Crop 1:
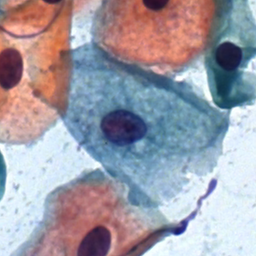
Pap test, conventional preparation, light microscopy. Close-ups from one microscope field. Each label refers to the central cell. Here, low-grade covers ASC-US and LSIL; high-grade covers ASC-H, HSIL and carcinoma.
{"grade": "NILM"}
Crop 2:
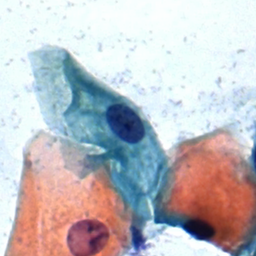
{"grade": "NILM"}
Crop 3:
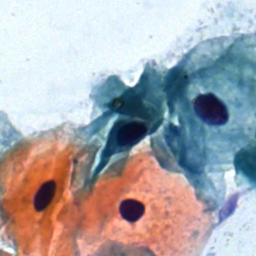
{"grade": "NILM"}
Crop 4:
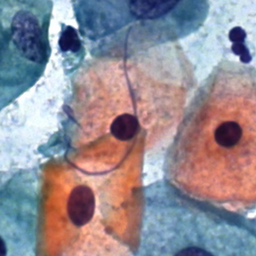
{"grade": "NILM"}
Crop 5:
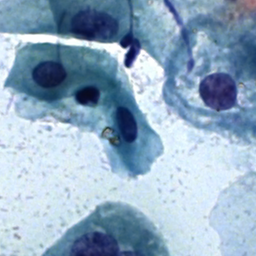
{"grade": "NILM"}
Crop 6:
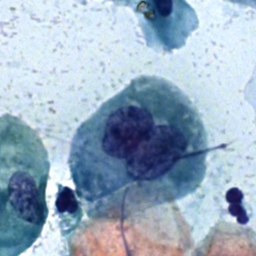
{"grade": "low-grade"}
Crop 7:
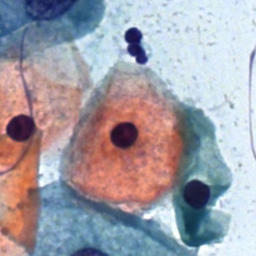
{"grade": "NILM"}
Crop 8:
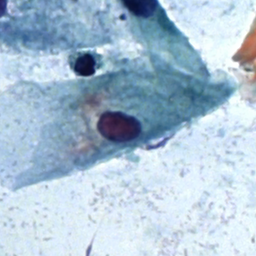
{"grade": "NILM"}